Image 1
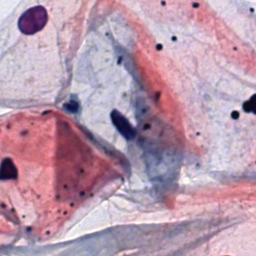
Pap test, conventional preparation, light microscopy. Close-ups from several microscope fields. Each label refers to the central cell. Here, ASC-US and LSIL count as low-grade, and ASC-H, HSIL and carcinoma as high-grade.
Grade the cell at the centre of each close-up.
Interpretation: negative for intraepithelial lesion or malignancy (NILM).
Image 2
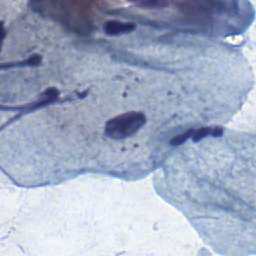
Negative for intraepithelial lesion or malignancy (NILM).
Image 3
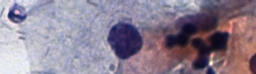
Seen here: negative for intraepithelial lesion or malignancy (NILM).